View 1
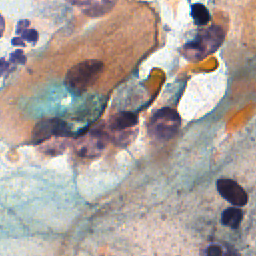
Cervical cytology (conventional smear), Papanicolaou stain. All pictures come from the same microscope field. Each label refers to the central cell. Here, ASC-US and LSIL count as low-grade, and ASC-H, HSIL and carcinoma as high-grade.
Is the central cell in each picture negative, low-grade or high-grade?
Read as negative for intraepithelial lesion or malignancy (NILM).
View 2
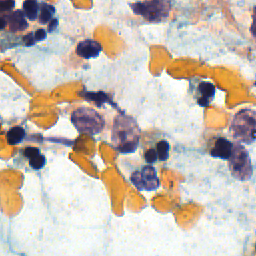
Negative for intraepithelial lesion or malignancy (NILM).
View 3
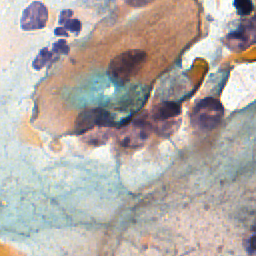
Read as negative for intraepithelial lesion or malignancy (NILM).
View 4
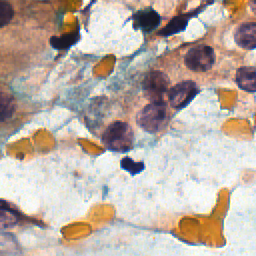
Negative for intraepithelial lesion or malignancy (NILM).